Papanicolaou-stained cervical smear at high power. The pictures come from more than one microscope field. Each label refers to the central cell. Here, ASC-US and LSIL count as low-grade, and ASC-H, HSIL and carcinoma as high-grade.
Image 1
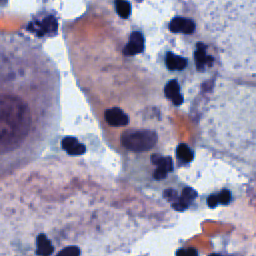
Negative for intraepithelial lesion or malignancy (NILM).
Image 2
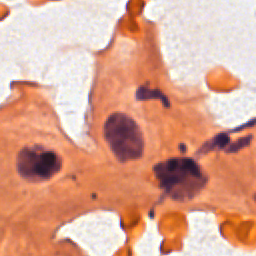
Read as low-grade range, ASC-US to LSIL.
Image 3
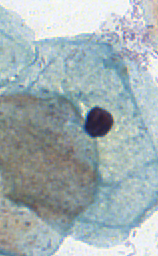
Interpretation: negative for intraepithelial lesion or malignancy (NILM).
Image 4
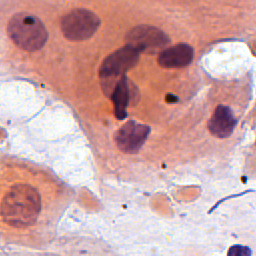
Read as negative for intraepithelial lesion or malignancy (NILM).
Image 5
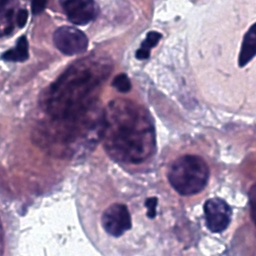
Read as low-grade range, ASC-US to LSIL.
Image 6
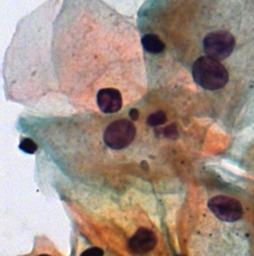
Classified as negative for intraepithelial lesion or malignancy (NILM).